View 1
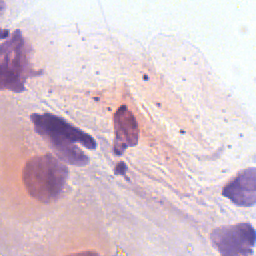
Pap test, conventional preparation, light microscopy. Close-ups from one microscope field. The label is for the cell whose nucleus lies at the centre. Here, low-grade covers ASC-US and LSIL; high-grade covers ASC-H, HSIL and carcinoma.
Grade: low-grade (ASC-US or LSIL)
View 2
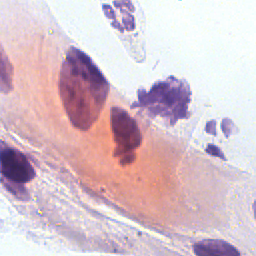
Grade: low-grade (ASC-US or LSIL)
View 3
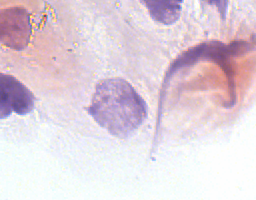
Grade: low-grade (ASC-US or LSIL)
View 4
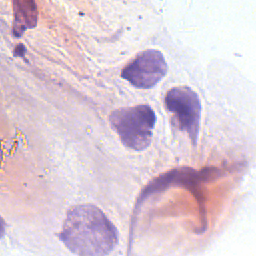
Grade: low-grade (ASC-US or LSIL)
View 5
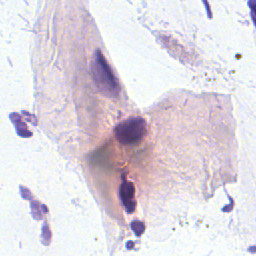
Grade: NILM